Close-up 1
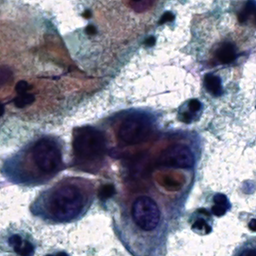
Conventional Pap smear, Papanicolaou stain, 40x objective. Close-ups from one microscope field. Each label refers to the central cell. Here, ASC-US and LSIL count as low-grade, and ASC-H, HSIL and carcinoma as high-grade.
High-grade (ASC-H or worse).
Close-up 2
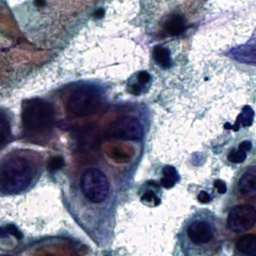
Seen here: high-grade (ASC-H or worse).
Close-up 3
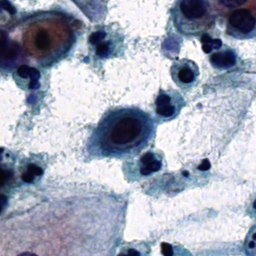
Classified as high-grade (ASC-H or worse).
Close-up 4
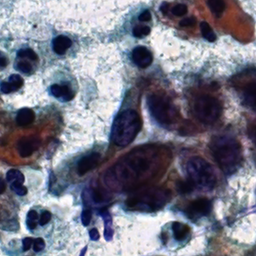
Seen here: high-grade (ASC-H or worse).
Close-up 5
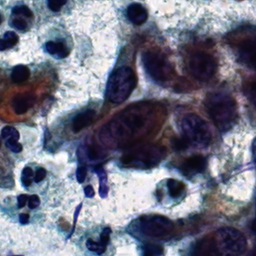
High-grade (ASC-H or worse).